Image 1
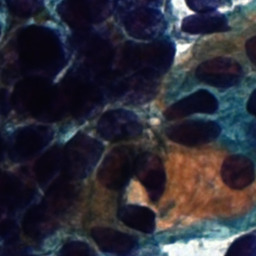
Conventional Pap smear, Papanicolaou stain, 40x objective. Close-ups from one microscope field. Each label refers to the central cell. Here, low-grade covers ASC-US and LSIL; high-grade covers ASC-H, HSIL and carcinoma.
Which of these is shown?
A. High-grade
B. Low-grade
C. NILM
A. High-grade
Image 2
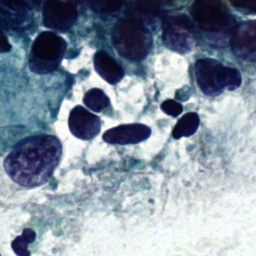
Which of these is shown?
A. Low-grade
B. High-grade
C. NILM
B. High-grade